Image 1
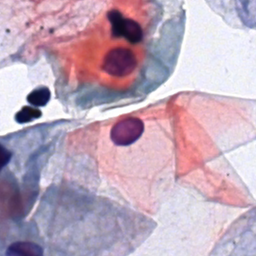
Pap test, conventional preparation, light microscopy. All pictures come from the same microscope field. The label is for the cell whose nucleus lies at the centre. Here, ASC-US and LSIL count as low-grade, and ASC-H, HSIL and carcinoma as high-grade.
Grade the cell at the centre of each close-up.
Seen here: NILM.
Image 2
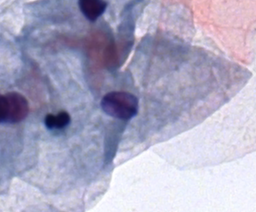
Interpretation: NILM.
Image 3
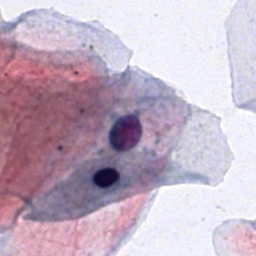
Classified as NILM.
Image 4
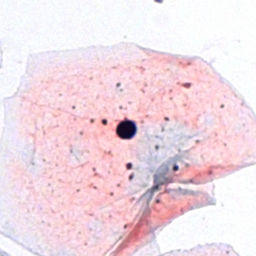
NILM.